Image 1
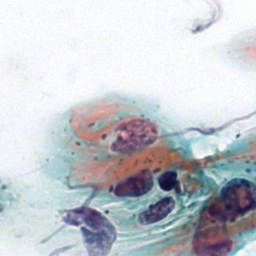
Papanicolaou-stained cervical smear at high power.
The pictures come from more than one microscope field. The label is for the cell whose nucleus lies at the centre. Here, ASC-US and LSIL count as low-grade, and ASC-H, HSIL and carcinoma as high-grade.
High-grade range, ASC-H to squamous cell carcinoma.
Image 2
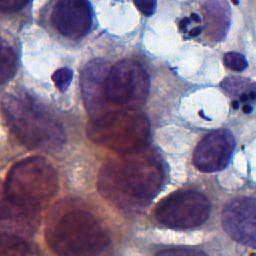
High-grade range, ASC-H to squamous cell carcinoma.
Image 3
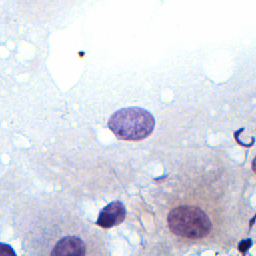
Classified as negative (NILM).